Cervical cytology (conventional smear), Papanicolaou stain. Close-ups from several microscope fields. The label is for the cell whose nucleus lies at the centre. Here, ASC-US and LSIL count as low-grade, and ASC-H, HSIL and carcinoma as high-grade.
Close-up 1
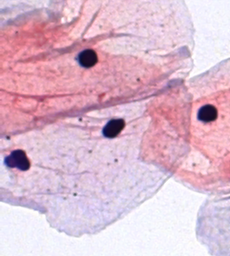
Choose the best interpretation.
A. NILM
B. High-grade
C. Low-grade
A. NILM
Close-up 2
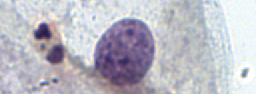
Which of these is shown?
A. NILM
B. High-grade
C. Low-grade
C. Low-grade
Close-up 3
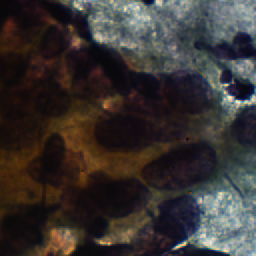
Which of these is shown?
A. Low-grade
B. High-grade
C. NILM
B. High-grade